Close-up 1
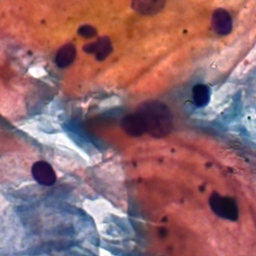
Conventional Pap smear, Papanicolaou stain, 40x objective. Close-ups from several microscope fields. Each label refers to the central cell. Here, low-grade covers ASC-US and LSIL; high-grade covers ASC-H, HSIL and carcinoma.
Interpretation: negative for intraepithelial lesion or malignancy (NILM).
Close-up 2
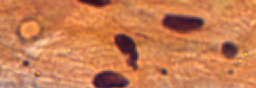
Read as negative for intraepithelial lesion or malignancy (NILM).
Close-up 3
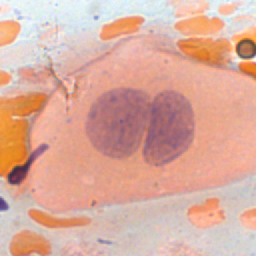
Low-grade.
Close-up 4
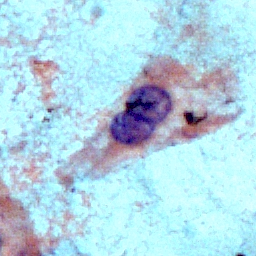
Low-grade.